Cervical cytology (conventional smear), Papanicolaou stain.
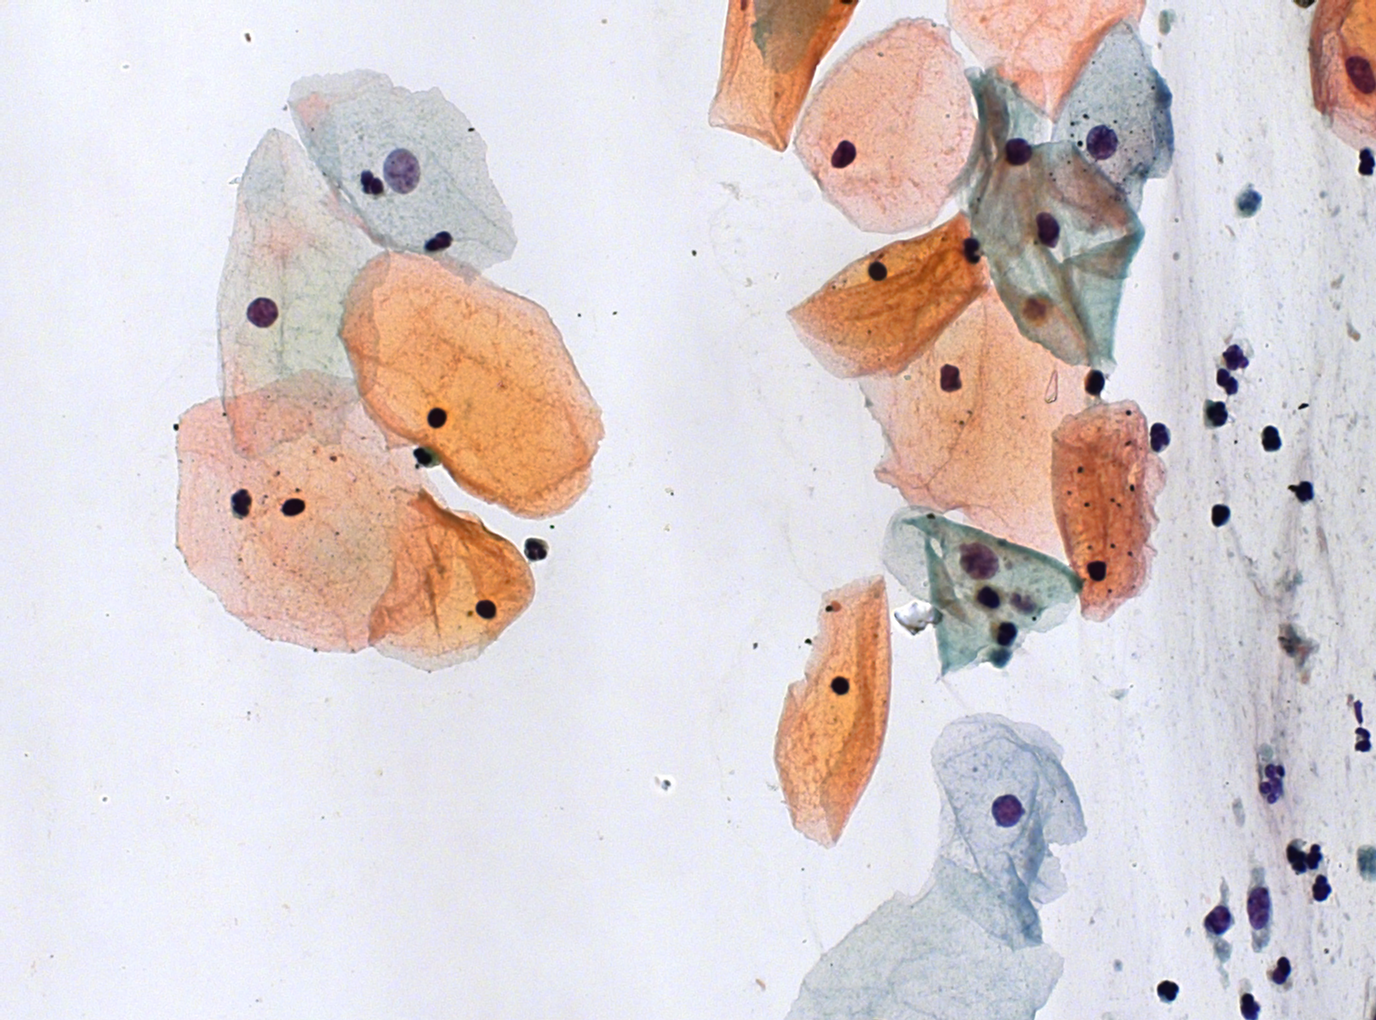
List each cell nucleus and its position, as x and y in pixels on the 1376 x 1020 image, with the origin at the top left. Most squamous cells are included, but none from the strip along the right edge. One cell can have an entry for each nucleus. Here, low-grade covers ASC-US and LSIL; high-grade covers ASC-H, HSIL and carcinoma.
1. NILM: x=1098, y=148
2. NILM: x=1020, y=153
3. NILM: x=839, y=154
4. NILM: x=400, y=173
5. NILM: x=1052, y=230
6. NILM: x=872, y=272
7. NILM: x=269, y=313
8. NILM: x=948, y=375
9. NILM: x=443, y=410
10. NILM: x=289, y=507
11. NILM: x=984, y=562
12. NILM: x=1095, y=564
13. NILM: x=485, y=605
14. NILM: x=837, y=691
15. NILM: x=1009, y=795
Most severe finding listed: negative (NILM).